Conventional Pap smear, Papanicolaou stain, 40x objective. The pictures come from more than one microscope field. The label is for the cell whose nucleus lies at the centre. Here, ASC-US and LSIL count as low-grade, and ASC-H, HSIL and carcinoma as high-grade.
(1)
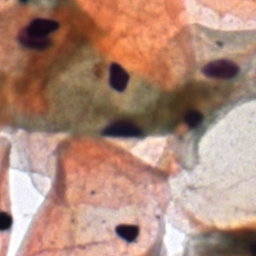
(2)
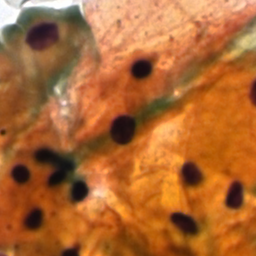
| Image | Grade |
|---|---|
| 1 | NILM |
| 2 | NILM |